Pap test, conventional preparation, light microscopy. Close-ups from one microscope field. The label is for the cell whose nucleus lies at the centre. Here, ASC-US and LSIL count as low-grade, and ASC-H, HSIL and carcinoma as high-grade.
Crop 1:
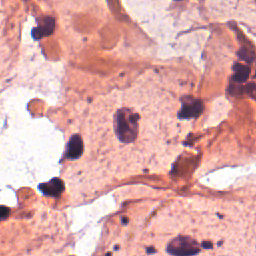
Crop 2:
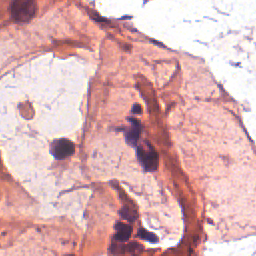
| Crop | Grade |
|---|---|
| 1 | negative (NILM) |
| 2 | negative (NILM) |